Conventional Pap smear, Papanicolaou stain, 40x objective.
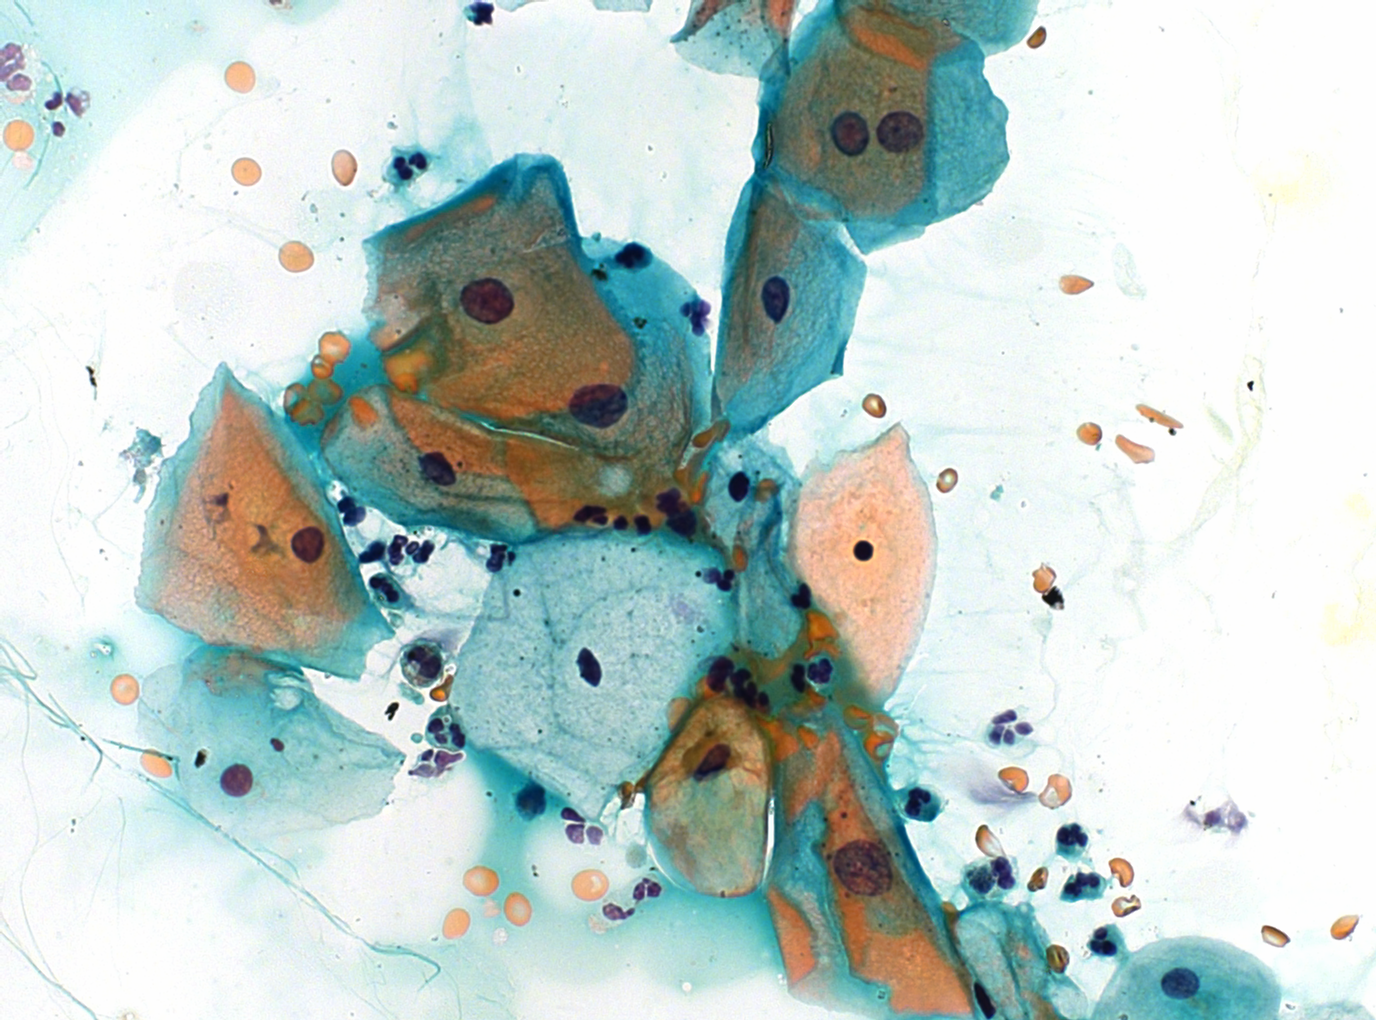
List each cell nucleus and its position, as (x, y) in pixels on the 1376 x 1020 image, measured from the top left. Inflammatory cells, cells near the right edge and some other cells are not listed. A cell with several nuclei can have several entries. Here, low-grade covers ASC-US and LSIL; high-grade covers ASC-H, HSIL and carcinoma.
Low-grade at (898, 132)
Low-grade at (848, 136)
NILM at (776, 295)
Low-grade at (487, 303)
Low-grade at (598, 410)
NILM at (440, 464)
NILM at (739, 487)
NILM at (307, 544)
NILM at (864, 550)
NILM at (589, 668)
NILM at (718, 757)
NILM at (235, 777)
NILM at (532, 798)
Low-grade at (862, 869)
NILM at (1179, 982)
NILM at (981, 1001)
Highest grade among these cells: atypical or low-grade squamous change (ASC-US or LSIL).